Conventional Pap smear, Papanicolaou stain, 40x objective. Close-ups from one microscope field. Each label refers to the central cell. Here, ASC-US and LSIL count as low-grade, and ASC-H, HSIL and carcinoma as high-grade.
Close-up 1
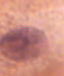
Grade: NILM
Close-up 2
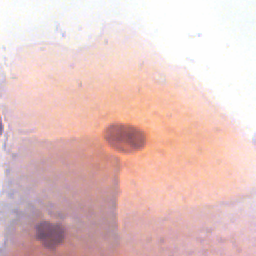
Grade: NILM